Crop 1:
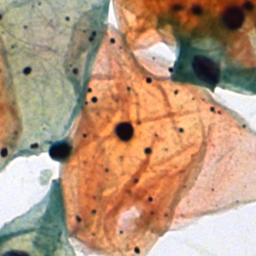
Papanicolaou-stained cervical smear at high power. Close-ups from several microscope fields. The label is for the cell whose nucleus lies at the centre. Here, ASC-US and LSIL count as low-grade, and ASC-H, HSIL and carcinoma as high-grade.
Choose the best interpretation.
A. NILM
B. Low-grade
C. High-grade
A. NILM
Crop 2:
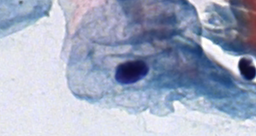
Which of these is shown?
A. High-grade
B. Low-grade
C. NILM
C. NILM